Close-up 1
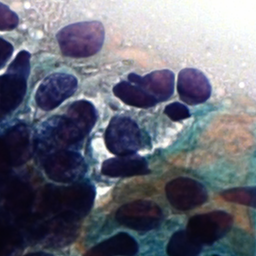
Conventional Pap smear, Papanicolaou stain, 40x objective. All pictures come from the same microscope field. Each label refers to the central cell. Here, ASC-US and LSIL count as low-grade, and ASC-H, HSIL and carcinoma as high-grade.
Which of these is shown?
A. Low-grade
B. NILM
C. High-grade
C. High-grade
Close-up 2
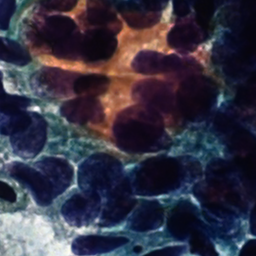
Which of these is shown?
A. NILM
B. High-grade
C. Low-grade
B. High-grade